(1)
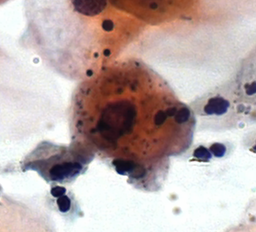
Pap test, conventional preparation, light microscopy.
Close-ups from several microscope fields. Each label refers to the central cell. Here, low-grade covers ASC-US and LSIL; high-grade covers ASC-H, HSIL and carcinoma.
Seen here: NILM.
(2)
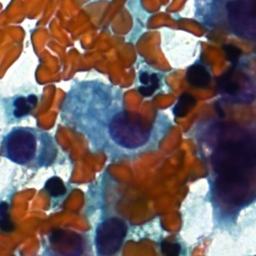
Read as NILM.
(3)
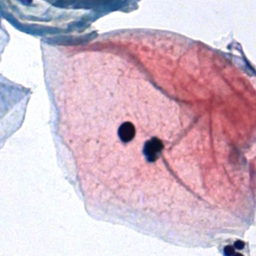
Read as NILM.